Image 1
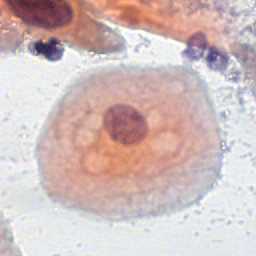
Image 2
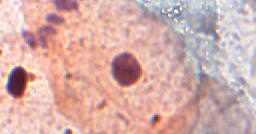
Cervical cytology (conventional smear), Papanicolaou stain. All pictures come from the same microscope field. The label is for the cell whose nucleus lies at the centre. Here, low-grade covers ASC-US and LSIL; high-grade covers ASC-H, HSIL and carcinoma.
Image 1: NILM
Image 2: NILM